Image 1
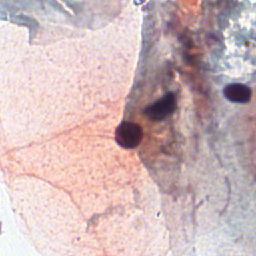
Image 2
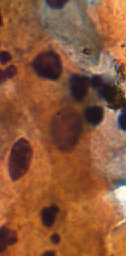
Papanicolaou-stained cervical smear at high power.
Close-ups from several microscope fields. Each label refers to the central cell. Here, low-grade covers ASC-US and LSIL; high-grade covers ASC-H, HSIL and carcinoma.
Image 1: NILM
Image 2: NILM